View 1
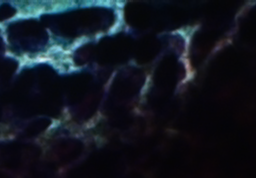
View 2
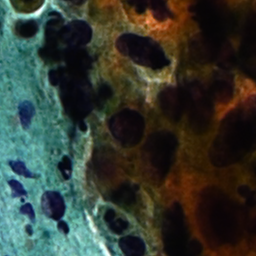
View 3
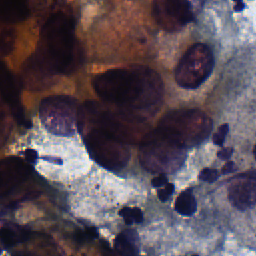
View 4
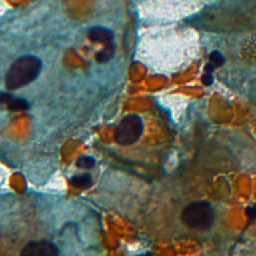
Cervical cytology (conventional smear), Papanicolaou stain.
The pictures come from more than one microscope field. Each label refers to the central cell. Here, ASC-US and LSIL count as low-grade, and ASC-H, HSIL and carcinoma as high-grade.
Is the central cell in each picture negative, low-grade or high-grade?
View 1: high-grade squamous abnormality (ASC-H, HSIL or carcinoma)
View 2: high-grade squamous abnormality (ASC-H, HSIL or carcinoma)
View 3: high-grade squamous abnormality (ASC-H, HSIL or carcinoma)
View 4: negative (NILM)